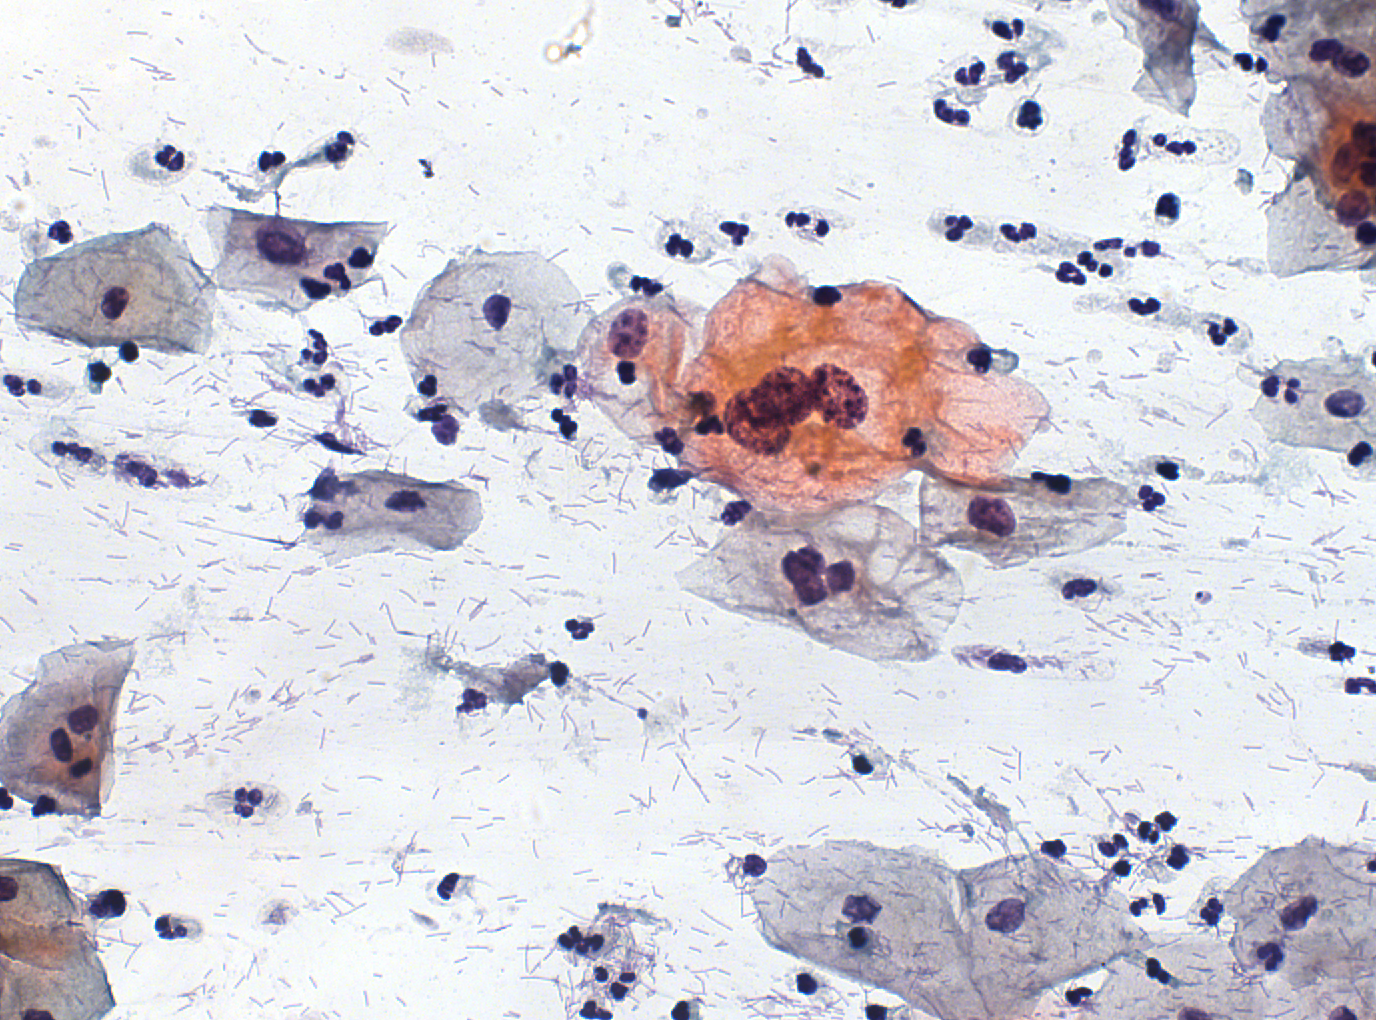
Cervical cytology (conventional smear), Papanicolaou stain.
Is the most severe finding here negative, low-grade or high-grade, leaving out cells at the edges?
Atypical or low-grade squamous change (ASC-US or LSIL).
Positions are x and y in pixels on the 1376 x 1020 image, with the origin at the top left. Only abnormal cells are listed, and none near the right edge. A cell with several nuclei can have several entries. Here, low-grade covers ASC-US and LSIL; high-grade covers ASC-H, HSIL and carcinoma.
1. Low-grade: x=628, y=329
2. Low-grade: x=787, y=392
3. Low-grade: x=845, y=393
4. Low-grade: x=759, y=420